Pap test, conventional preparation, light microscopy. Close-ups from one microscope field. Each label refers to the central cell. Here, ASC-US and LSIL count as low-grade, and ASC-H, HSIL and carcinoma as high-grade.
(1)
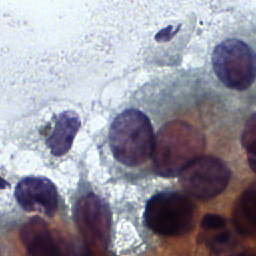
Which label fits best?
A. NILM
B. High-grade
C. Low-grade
B. High-grade
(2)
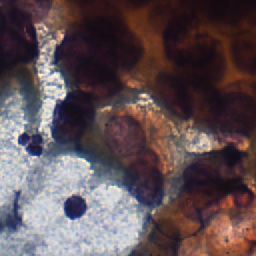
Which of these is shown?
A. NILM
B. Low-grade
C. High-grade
C. High-grade
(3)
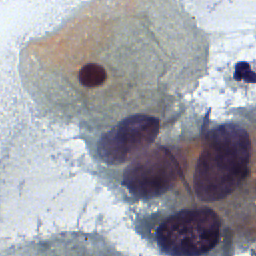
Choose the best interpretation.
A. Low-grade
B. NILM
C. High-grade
C. High-grade